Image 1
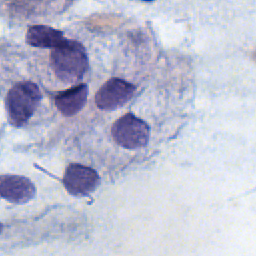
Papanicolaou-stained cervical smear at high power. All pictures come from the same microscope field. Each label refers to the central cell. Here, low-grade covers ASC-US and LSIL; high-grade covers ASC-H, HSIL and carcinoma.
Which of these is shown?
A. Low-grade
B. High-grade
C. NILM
C. NILM
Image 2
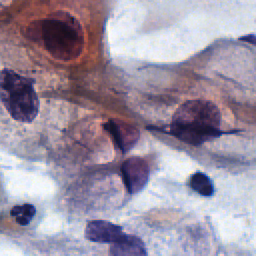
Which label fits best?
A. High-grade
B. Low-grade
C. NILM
C. NILM